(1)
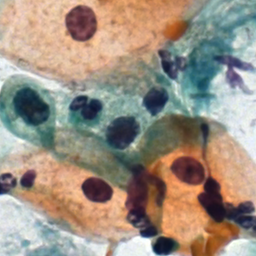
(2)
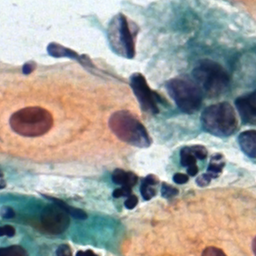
Conventional Pap smear, Papanicolaou stain, 40x objective.
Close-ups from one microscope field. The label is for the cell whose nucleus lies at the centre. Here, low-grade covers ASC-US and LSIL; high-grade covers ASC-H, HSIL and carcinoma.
{"image_1": "NILM", "image_2": "NILM"}